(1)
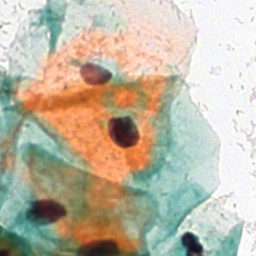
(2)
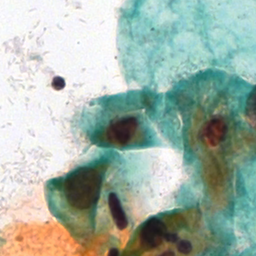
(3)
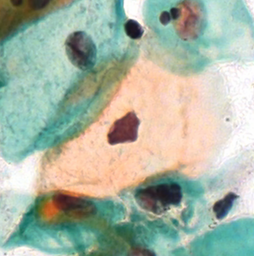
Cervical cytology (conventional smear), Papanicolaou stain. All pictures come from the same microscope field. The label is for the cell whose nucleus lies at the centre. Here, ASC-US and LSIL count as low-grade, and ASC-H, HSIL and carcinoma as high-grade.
Image 1: negative (NILM)
Image 2: negative (NILM)
Image 3: negative (NILM)